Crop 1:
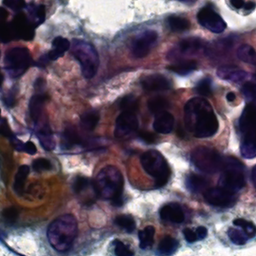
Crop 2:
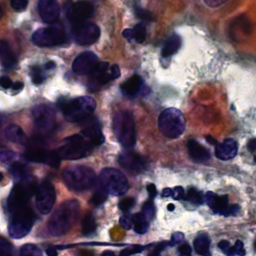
Pap test, conventional preparation, light microscopy.
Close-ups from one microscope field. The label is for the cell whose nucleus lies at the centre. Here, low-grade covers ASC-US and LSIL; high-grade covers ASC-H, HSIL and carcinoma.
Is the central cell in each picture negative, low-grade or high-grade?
Crop 1: high-grade
Crop 2: high-grade